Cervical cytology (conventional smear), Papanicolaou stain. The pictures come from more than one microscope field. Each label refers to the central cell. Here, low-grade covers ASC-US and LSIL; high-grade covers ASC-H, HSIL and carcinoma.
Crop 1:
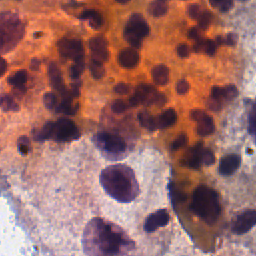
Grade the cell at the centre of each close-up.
Atypical or low-grade squamous change (ASC-US or LSIL).
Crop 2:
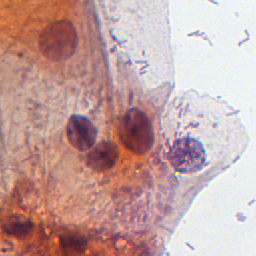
Classified as negative for intraepithelial lesion or malignancy (NILM).